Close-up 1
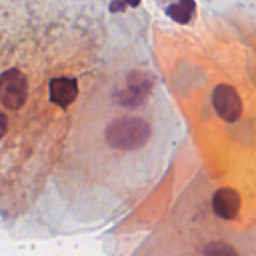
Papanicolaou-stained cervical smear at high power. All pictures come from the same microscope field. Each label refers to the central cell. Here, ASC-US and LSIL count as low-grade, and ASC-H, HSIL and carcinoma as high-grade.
Grade: NILM
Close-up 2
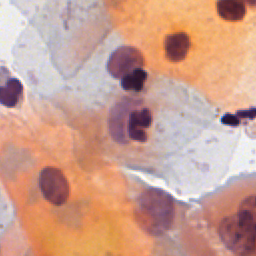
Grade: NILM
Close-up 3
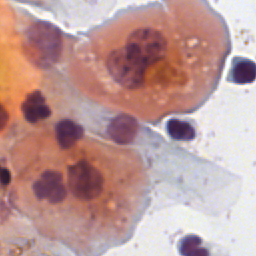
Grade: NILM
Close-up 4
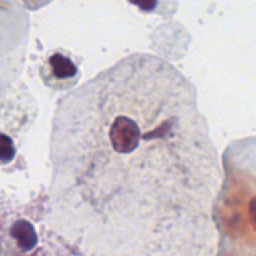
Grade: NILM
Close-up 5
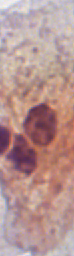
Grade: NILM
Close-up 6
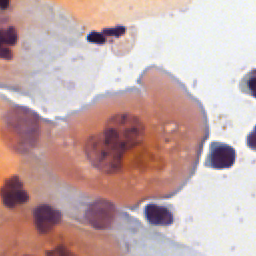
Grade: low-grade